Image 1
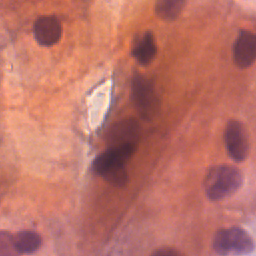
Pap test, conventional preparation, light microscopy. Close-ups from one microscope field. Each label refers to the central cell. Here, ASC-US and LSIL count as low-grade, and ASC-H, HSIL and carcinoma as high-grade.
Seen here: NILM.
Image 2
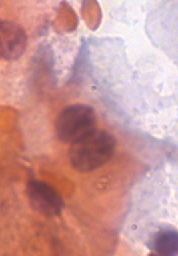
Seen here: NILM.
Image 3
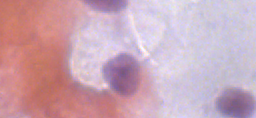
Seen here: NILM.
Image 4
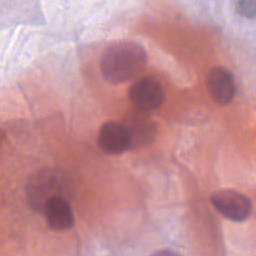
Read as NILM.
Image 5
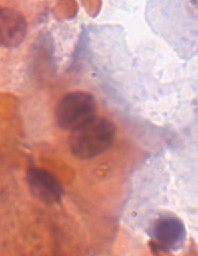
Classified as NILM.